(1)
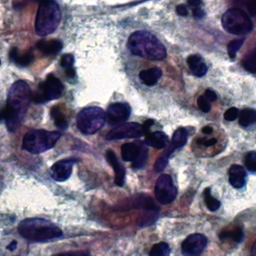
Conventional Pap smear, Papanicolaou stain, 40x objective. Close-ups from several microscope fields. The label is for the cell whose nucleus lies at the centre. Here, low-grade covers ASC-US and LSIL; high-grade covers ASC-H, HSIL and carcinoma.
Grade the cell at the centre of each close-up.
Read as high-grade.
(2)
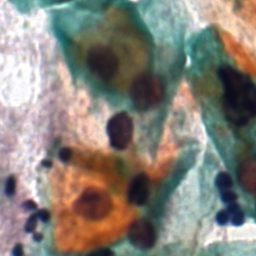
Seen here: negative (NILM).
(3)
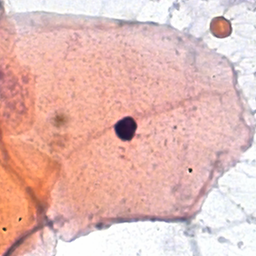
Interpretation: negative (NILM).
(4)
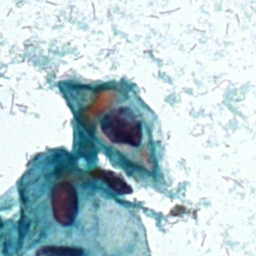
Classified as negative (NILM).